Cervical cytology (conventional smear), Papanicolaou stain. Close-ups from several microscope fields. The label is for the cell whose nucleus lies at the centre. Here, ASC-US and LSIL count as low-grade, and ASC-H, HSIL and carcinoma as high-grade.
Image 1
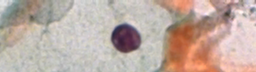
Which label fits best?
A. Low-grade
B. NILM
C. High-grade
B. NILM
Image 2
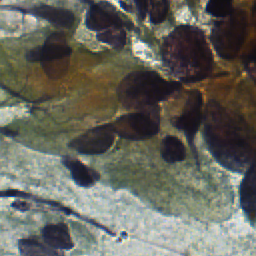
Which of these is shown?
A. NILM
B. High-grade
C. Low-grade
A. NILM